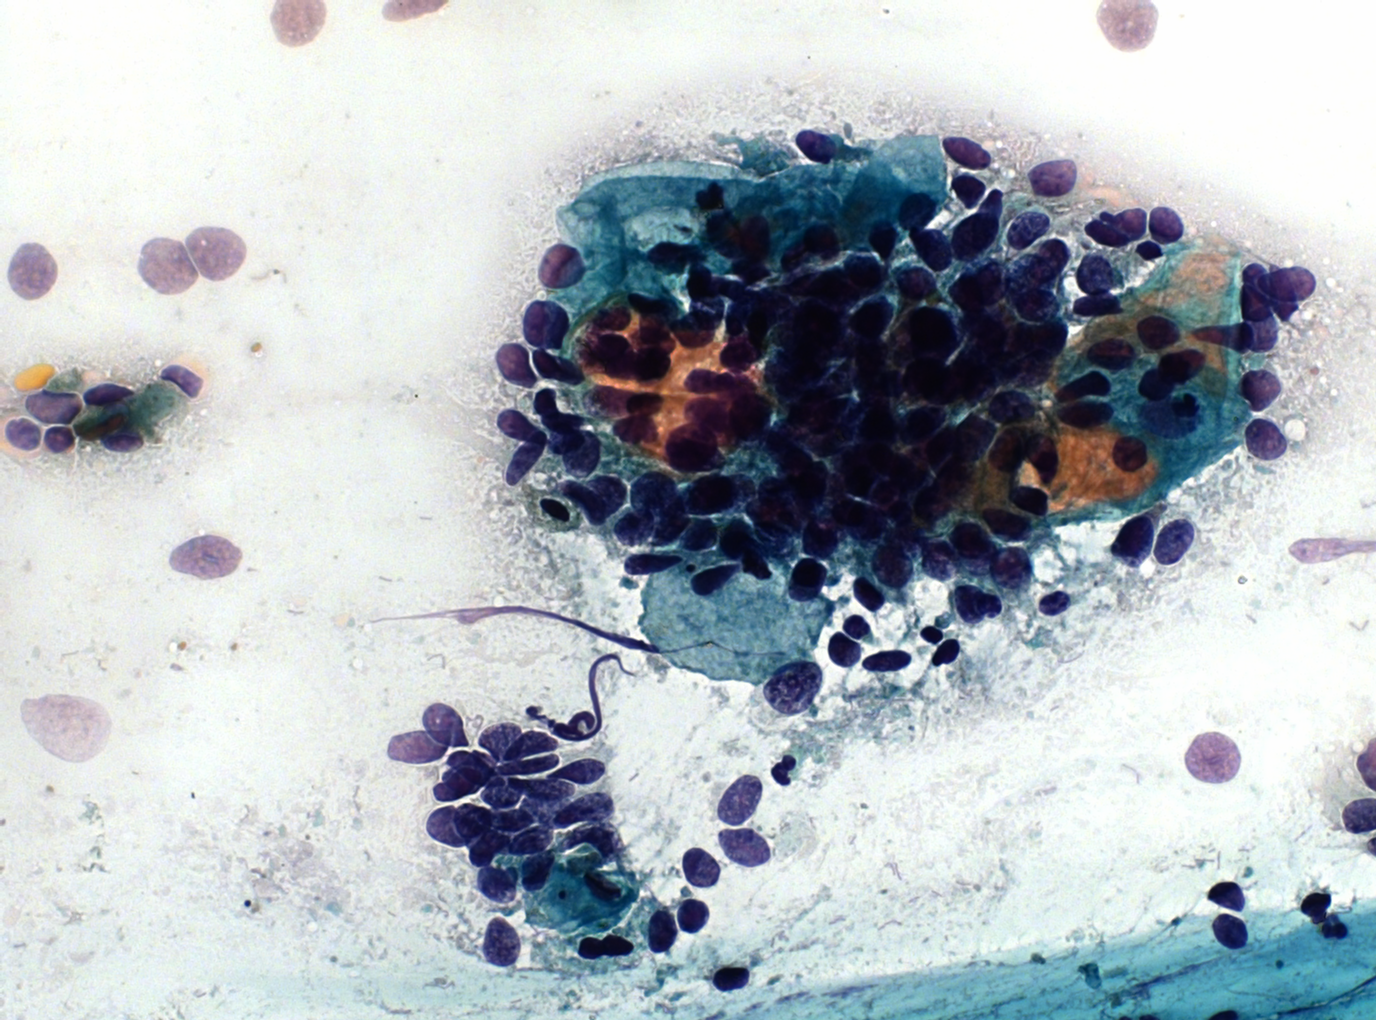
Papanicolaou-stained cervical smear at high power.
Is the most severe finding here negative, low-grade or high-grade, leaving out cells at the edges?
High-grade (ASC-H or worse).
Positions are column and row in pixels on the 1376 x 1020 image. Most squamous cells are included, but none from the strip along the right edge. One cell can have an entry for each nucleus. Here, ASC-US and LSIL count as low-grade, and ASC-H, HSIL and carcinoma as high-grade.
High-grade (ASC-H or worse): column 815, row 140; column 959, row 143; column 1052, row 182; column 918, row 204; column 1169, row 218; column 978, row 227; column 724, row 230; column 1107, row 230; column 884, row 234; column 754, row 239; column 672, row 246; column 939, row 249; column 1046, row 249; column 564, row 257; column 861, row 267; column 1100, row 267; column 1029, row 273; column 918, row 284; column 1049, row 305; column 653, row 309; column 875, row 309; column 549, row 324; column 687, row 327; column 1220, row 329; column 1152, row 333; column 1121, row 354; column 513, row 362; column 564, row 368; column 1179, row 368; column 1155, row 378; column 1082, row 387; column 1263, row 389; column 57, row 404; column 1089, row 408; column 1020, row 410; column 759, row 415; column 561, row 416; column 922, row 416; column 521, row 420; column 22, row 432; column 58, row 433; column 1268, row 436; column 584, row 447; column 681, row 447; column 1124, row 447; column 1014, row 450; column 1040, row 452; column 522, row 456; column 614, row 489; column 1028, row 491; column 704, row 495; column 594, row 501; column 859, row 515; column 1004, row 518; column 699, row 533; column 732, row 534; column 1139, row 534; column 817, row 537; column 969, row 540; column 1166, row 540; column 654, row 557; column 951, row 560; column 893, row 567; column 1002, row 567; column 807, row 576; column 711, row 584; column 977, row 602; column 837, row 643; column 888, row 655; column 782, row 679; column 449, row 725; column 503, row 734; column 534, row 740; column 422, row 745; column 465, row 761; column 528, row 764; column 578, row 772; column 540, row 782; column 458, row 784; column 740, row 797; column 591, row 812; column 455, row 823; column 530, row 838; column 593, row 841; column 491, row 844; column 756, row 844; column 698, row 865; column 539, row 866; column 540, row 874; column 497, row 881; column 684, row 922; column 659, row 935; column 498, row 938; column 591, row 944; column 621, row 944
Listed nuclei by grade: 95 high-grade.